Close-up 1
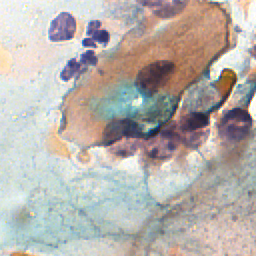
Cervical cytology (conventional smear), Papanicolaou stain.
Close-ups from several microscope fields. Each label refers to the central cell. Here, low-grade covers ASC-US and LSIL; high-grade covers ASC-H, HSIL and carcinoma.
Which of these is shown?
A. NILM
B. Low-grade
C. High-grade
A. NILM
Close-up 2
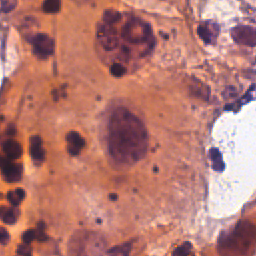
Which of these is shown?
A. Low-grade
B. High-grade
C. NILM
A. Low-grade